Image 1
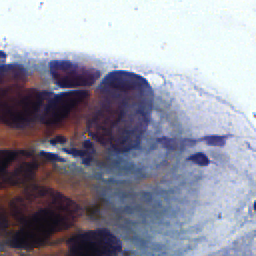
Papanicolaou-stained cervical smear at high power.
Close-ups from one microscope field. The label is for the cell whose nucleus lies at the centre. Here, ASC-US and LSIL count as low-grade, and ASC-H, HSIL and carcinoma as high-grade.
{"grade": "high-grade"}
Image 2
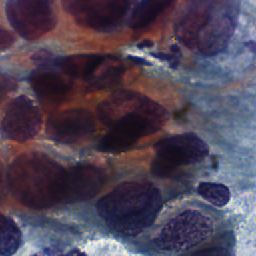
{"grade": "high-grade"}
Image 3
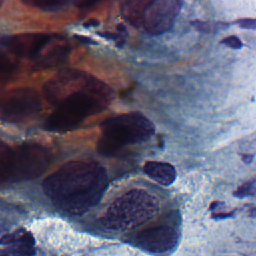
{"grade": "high-grade"}
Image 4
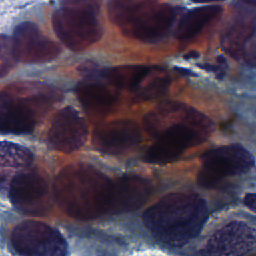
{"grade": "high-grade"}
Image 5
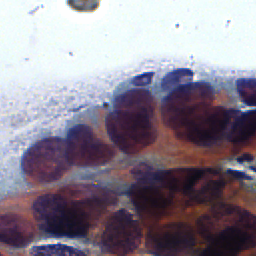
{"grade": "high-grade"}